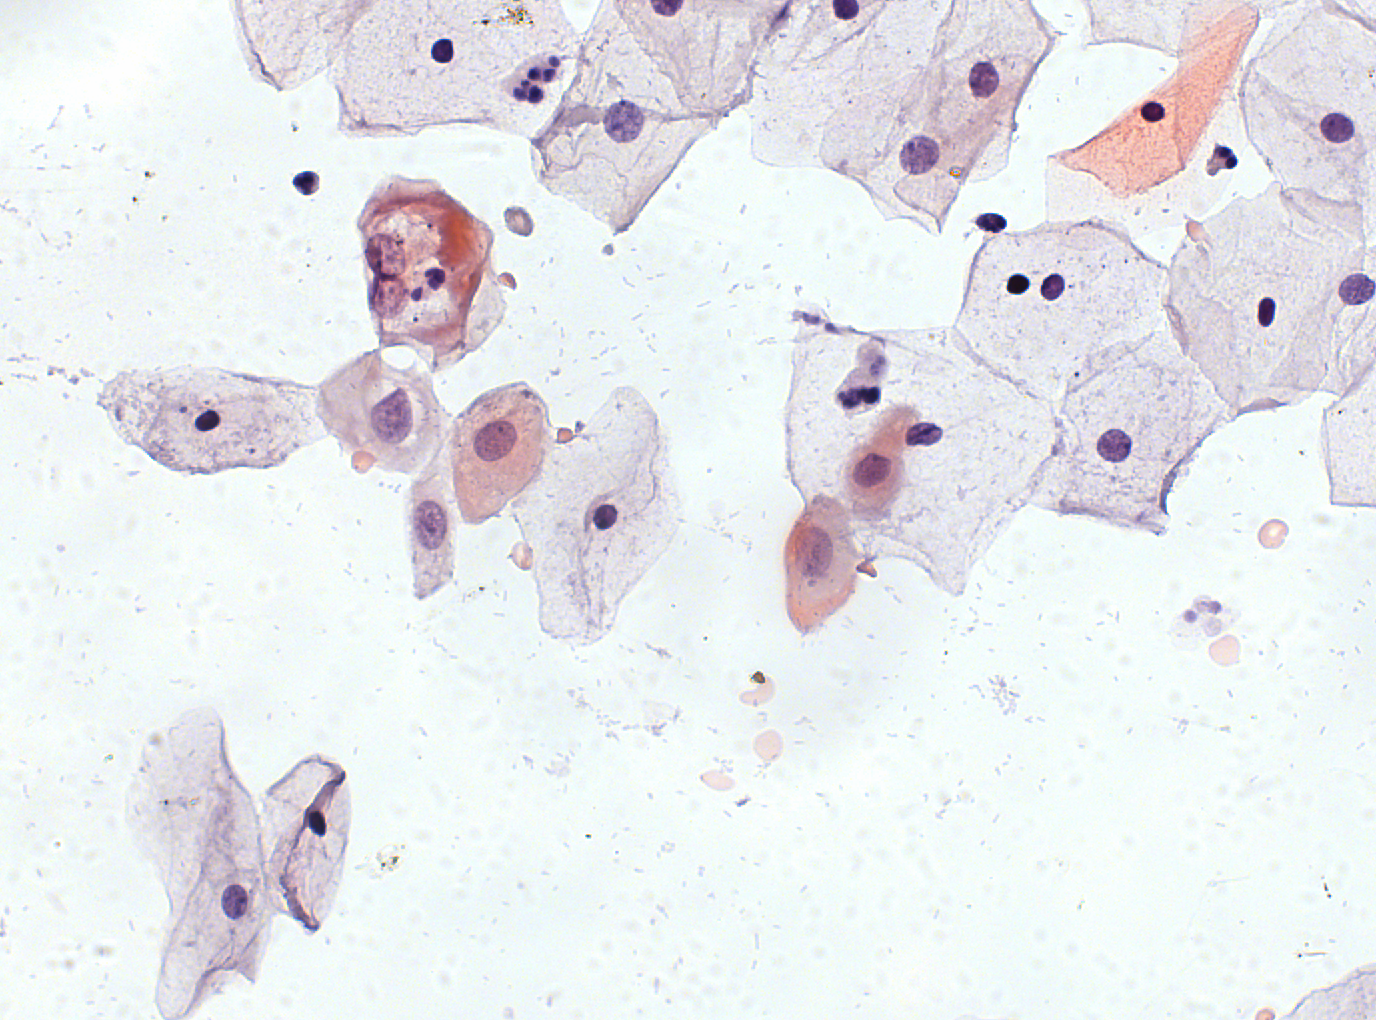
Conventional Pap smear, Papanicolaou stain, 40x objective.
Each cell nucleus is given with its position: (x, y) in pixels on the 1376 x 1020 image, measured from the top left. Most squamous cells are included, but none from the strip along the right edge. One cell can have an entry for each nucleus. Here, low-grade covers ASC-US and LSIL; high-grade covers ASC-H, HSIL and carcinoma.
NILM at (847, 6)
NILM at (447, 45)
NILM at (989, 76)
NILM at (1156, 112)
NILM at (614, 121)
NILM at (918, 151)
Low-grade at (382, 253)
NILM at (1051, 286)
Low-grade at (391, 297)
NILM at (1268, 314)
Low-grade at (392, 415)
NILM at (207, 418)
NILM at (923, 432)
Low-grade at (497, 440)
NILM at (1109, 446)
Low-grade at (872, 474)
NILM at (431, 518)
NILM at (594, 522)
Low-grade at (819, 549)
NILM at (316, 820)
NILM at (233, 897)
Listed nuclei by grade: 15 NILM and 6 low-grade.
Highest grade among these cells: atypical or low-grade squamous change (ASC-US or LSIL).